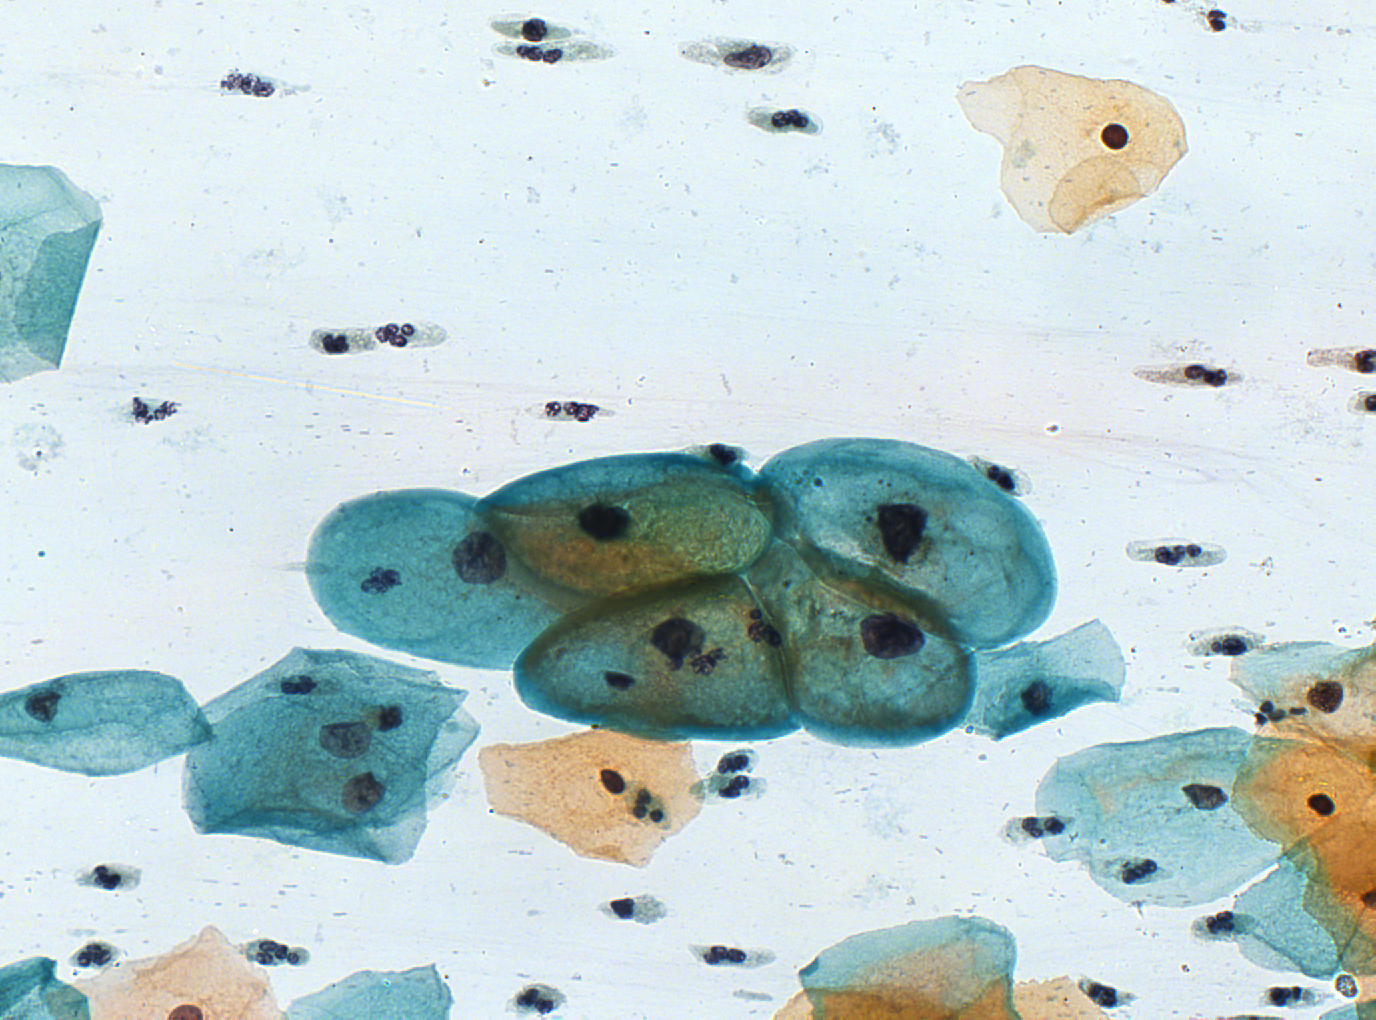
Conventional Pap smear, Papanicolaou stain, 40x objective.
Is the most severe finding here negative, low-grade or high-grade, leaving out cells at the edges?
Low-grade range, ASC-US to LSIL.
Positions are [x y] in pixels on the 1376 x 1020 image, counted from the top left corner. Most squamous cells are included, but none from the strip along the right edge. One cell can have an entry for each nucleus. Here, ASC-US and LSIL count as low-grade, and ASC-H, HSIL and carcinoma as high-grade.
- [1112 137]: NILM
- [604 522]: low-grade
- [904 533]: low-grade
- [479 560]: low-grade
- [678 634]: low-grade
- [895 636]: low-grade
- [43 701]: NILM
- [350 737]: NILM
- [618 780]: NILM
- [363 795]: NILM
- [1205 801]: NILM